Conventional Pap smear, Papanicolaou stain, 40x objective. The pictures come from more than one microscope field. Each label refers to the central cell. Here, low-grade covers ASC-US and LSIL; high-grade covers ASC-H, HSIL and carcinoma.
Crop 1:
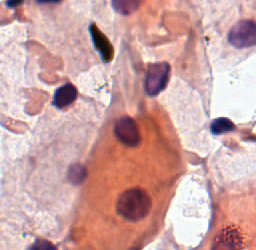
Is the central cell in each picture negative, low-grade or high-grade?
Negative (NILM).
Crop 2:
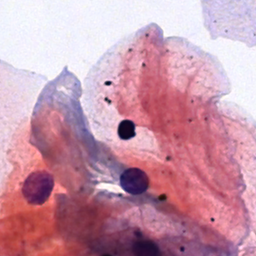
Read as negative (NILM).
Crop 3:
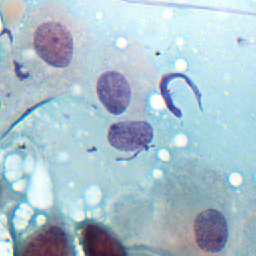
Read as negative (NILM).
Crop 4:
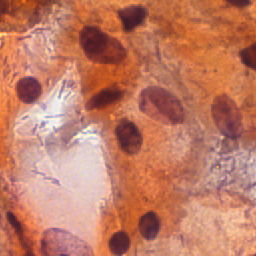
Seen here: negative (NILM).
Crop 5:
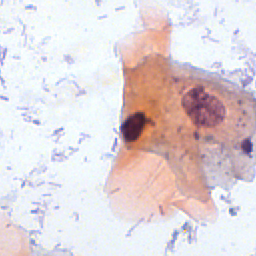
Seen here: negative (NILM).
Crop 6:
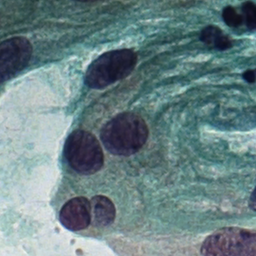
Low-grade range, ASC-US to LSIL.
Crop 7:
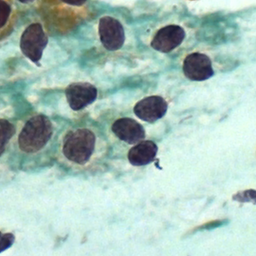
Classified as negative (NILM).
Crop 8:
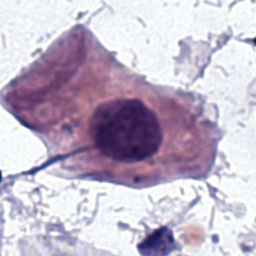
Interpretation: low-grade range, ASC-US to LSIL.